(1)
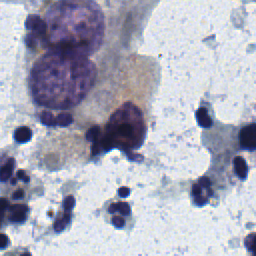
Conventional Pap smear, Papanicolaou stain, 40x objective.
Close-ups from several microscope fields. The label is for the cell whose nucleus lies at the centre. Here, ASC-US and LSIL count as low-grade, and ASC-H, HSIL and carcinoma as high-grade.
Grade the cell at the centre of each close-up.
Seen here: low-grade range, ASC-US to LSIL.
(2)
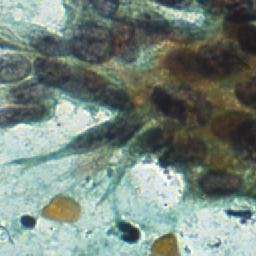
Read as high-grade range, ASC-H to squamous cell carcinoma.
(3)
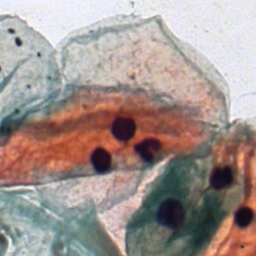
NILM.
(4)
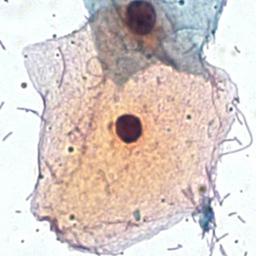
Read as NILM.
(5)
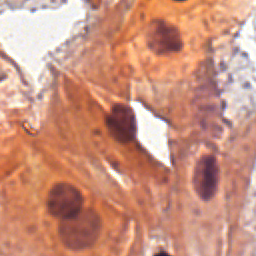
Seen here: NILM.
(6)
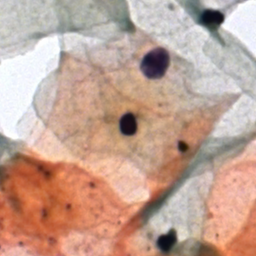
NILM.